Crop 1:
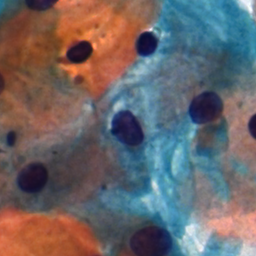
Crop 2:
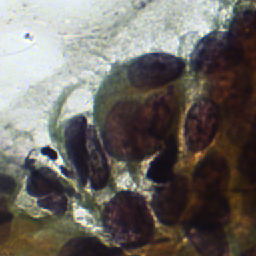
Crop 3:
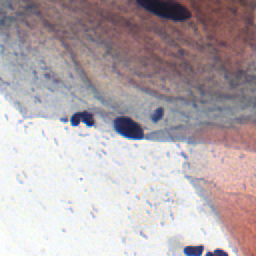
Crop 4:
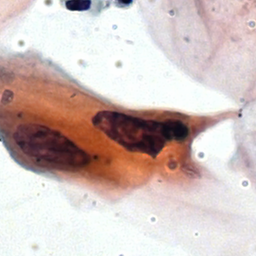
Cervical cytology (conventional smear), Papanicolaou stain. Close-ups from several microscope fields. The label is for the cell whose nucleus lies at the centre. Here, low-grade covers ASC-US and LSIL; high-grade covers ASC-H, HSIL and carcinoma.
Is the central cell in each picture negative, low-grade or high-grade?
Crop 1: negative (NILM)
Crop 2: high-grade (ASC-H or worse)
Crop 3: negative (NILM)
Crop 4: low-grade